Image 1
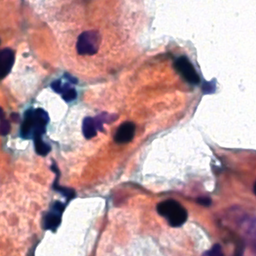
Papanicolaou-stained cervical smear at high power.
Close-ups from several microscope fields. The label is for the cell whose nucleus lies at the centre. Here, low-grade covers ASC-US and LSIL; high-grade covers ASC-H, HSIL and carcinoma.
Grade: negative (NILM)
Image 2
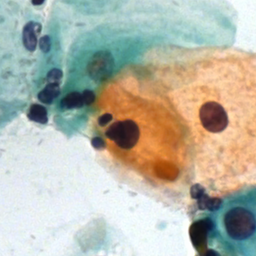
Grade: negative (NILM)
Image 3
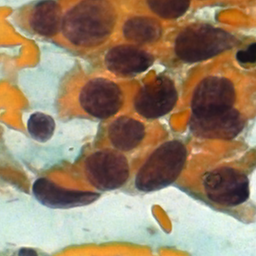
Grade: high-grade squamous abnormality (ASC-H, HSIL or carcinoma)
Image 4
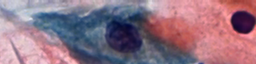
Grade: negative (NILM)
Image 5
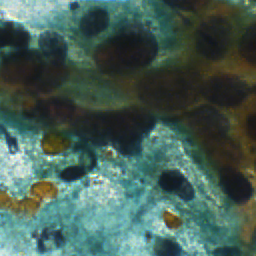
Grade: high-grade squamous abnormality (ASC-H, HSIL or carcinoma)
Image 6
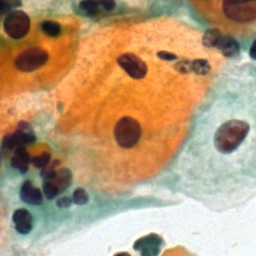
Grade: negative (NILM)
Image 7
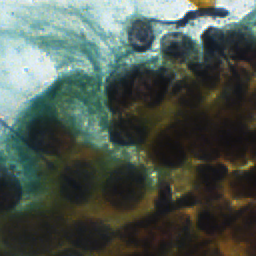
Grade: high-grade squamous abnormality (ASC-H, HSIL or carcinoma)
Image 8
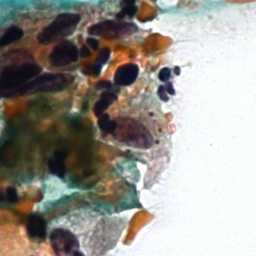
Grade: high-grade squamous abnormality (ASC-H, HSIL or carcinoma)